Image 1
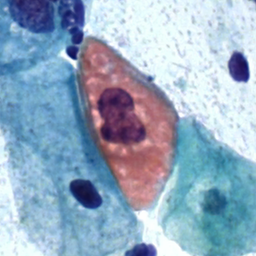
Cervical cytology (conventional smear), Papanicolaou stain.
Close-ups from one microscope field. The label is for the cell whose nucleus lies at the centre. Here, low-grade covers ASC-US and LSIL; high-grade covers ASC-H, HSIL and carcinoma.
Low-grade.
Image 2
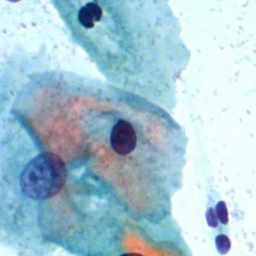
Seen here: negative for intraepithelial lesion or malignancy (NILM).